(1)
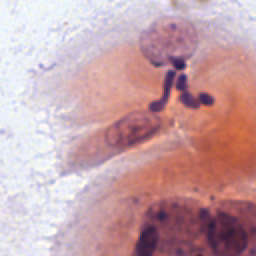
Pap test, conventional preparation, light microscopy.
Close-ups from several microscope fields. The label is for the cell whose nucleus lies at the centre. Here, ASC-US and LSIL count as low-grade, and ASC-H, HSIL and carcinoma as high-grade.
Seen here: NILM.
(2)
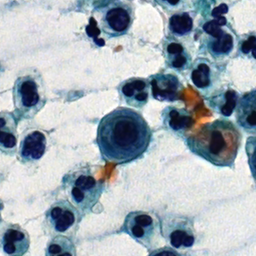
Classified as high-grade.
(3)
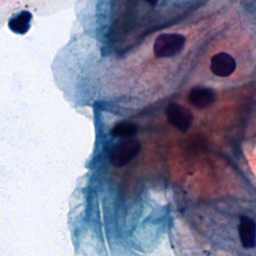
Read as NILM.
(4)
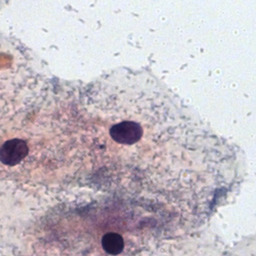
NILM.
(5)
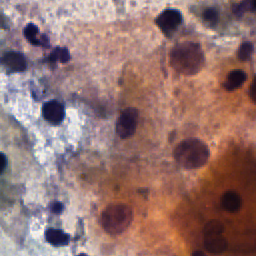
NILM.
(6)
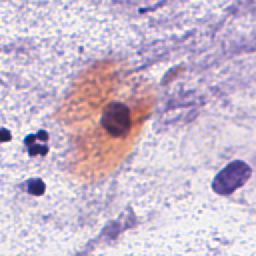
Seen here: NILM.